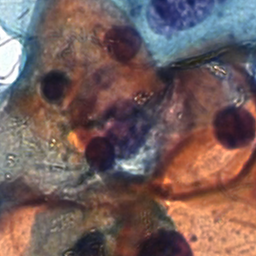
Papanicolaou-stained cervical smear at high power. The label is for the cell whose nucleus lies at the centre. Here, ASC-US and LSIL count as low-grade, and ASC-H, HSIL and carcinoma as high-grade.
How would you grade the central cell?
Classified as low-grade.